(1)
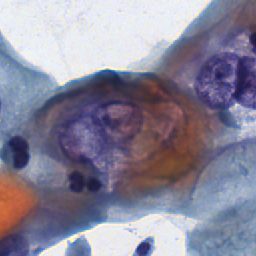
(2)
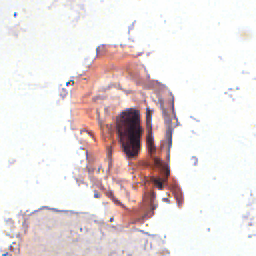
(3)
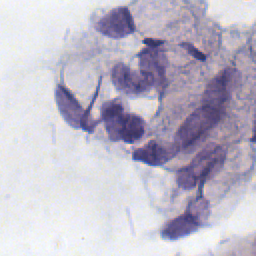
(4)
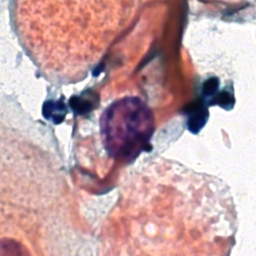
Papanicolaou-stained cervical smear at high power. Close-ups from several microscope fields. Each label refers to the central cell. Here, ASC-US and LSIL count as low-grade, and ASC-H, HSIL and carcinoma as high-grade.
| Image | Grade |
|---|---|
| 1 | low-grade (ASC-US or LSIL) |
| 2 | low-grade (ASC-US or LSIL) |
| 3 | negative (NILM) |
| 4 | low-grade (ASC-US or LSIL) |